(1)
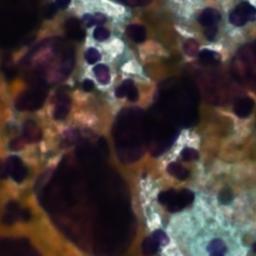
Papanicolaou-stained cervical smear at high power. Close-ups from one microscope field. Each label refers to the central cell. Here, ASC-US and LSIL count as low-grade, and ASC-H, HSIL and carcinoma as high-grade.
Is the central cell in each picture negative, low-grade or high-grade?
Read as high-grade (ASC-H or worse).
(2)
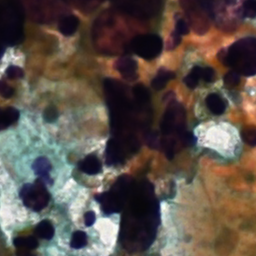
Interpretation: high-grade (ASC-H or worse).
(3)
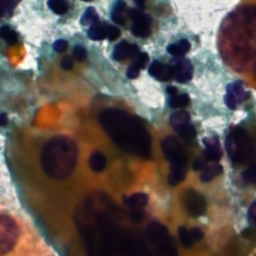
High-grade (ASC-H or worse).
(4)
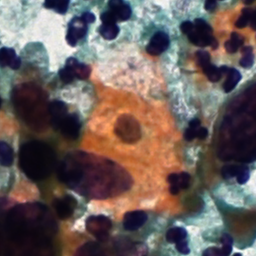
Read as NILM.
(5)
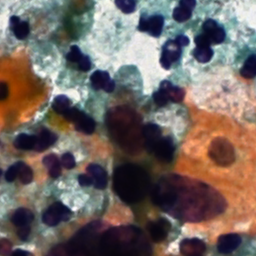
Classified as high-grade (ASC-H or worse).
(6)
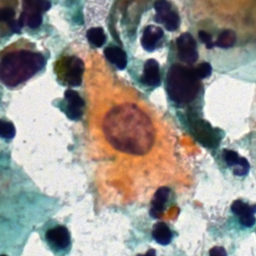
Low-grade (ASC-US or LSIL).
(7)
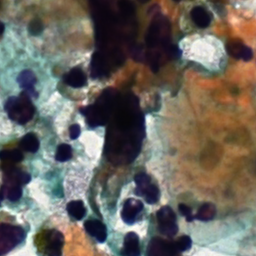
Read as high-grade (ASC-H or worse).
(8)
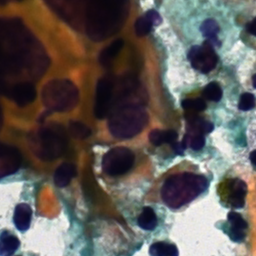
Interpretation: high-grade (ASC-H or worse).